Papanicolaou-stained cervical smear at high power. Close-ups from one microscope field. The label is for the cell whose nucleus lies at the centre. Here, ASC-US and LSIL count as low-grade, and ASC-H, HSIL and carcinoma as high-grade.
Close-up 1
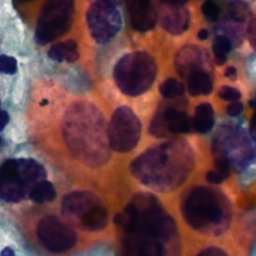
Seen here: high-grade.
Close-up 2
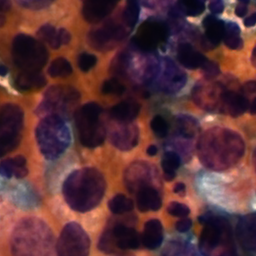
Classified as high-grade.
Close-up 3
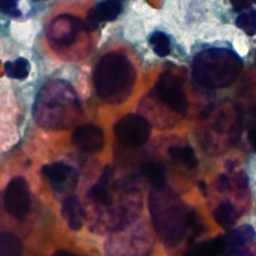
Classified as high-grade.
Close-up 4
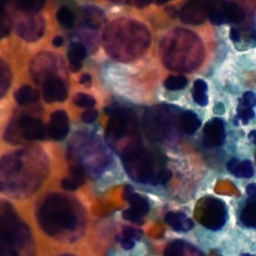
High-grade.
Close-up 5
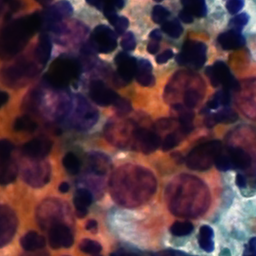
Classified as high-grade.